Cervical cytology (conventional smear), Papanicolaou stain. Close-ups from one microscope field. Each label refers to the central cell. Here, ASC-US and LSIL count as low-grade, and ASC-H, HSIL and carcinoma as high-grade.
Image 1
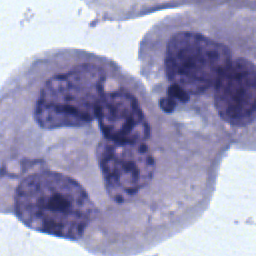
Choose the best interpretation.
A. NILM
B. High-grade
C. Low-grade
C. Low-grade
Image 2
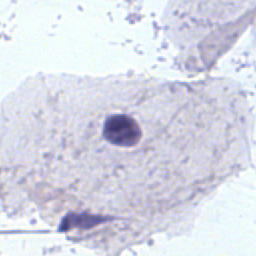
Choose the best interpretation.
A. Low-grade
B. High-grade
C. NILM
C. NILM